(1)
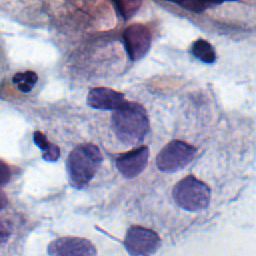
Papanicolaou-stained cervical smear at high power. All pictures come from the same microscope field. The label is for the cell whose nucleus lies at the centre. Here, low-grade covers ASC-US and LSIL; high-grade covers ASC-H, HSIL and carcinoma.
Negative (NILM).
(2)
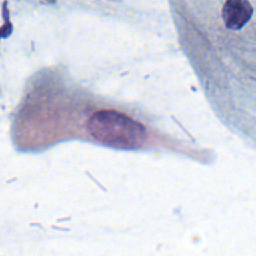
Read as negative (NILM).
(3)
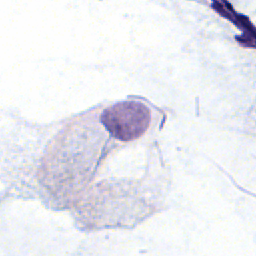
Negative (NILM).